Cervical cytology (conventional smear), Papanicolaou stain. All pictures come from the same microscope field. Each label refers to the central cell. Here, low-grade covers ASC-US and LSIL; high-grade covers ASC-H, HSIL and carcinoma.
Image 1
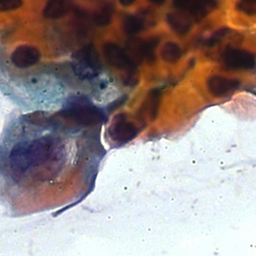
Interpretation: low-grade range, ASC-US to LSIL.
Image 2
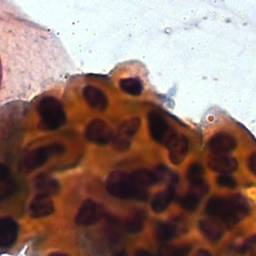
Classified as low-grade range, ASC-US to LSIL.
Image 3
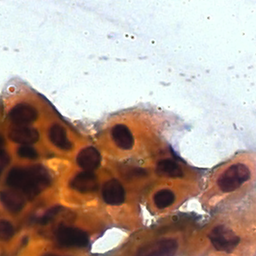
Interpretation: low-grade range, ASC-US to LSIL.
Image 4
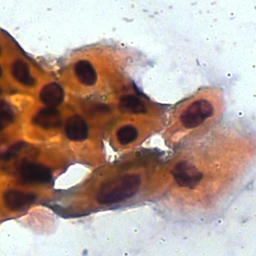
Seen here: low-grade range, ASC-US to LSIL.
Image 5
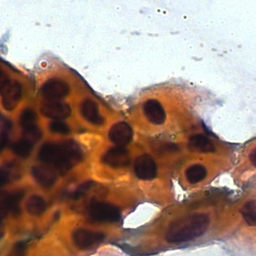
Low-grade range, ASC-US to LSIL.
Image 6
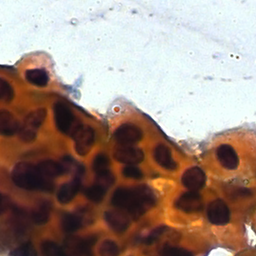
Read as low-grade range, ASC-US to LSIL.
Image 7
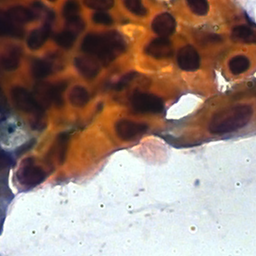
Interpretation: low-grade range, ASC-US to LSIL.
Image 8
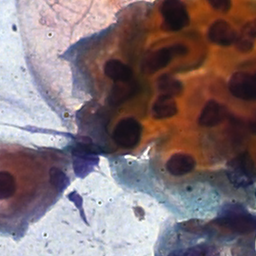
Seen here: low-grade range, ASC-US to LSIL.